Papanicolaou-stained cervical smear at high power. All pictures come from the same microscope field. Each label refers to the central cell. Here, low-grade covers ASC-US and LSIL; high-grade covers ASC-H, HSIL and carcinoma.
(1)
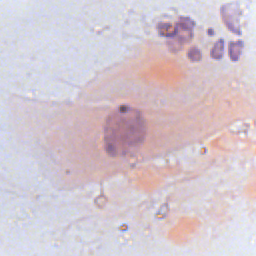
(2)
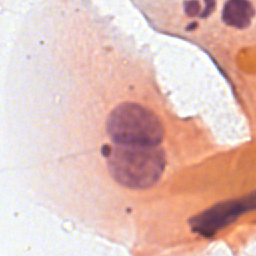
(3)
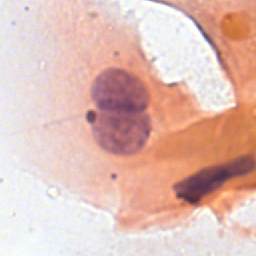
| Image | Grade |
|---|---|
| 1 | negative (NILM) |
| 2 | low-grade (ASC-US or LSIL) |
| 3 | low-grade (ASC-US or LSIL) |